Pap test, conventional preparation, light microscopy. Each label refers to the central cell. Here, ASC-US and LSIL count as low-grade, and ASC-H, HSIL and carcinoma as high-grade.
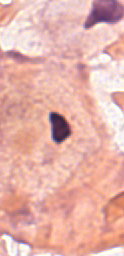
NILM.